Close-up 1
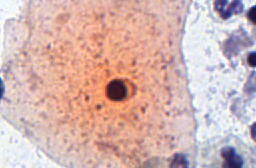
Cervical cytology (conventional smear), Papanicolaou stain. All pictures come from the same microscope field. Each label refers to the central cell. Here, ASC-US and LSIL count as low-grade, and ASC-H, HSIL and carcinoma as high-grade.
Grade: negative (NILM)
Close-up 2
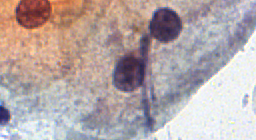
Grade: negative (NILM)
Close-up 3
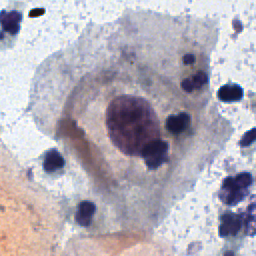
Grade: low-grade
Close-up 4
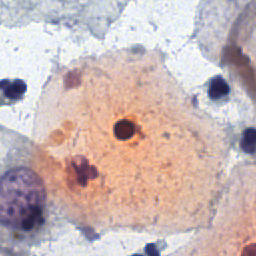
Grade: negative (NILM)
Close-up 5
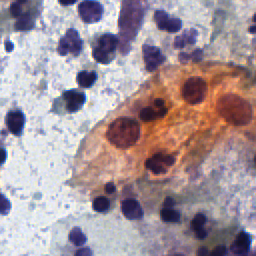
Grade: negative (NILM)